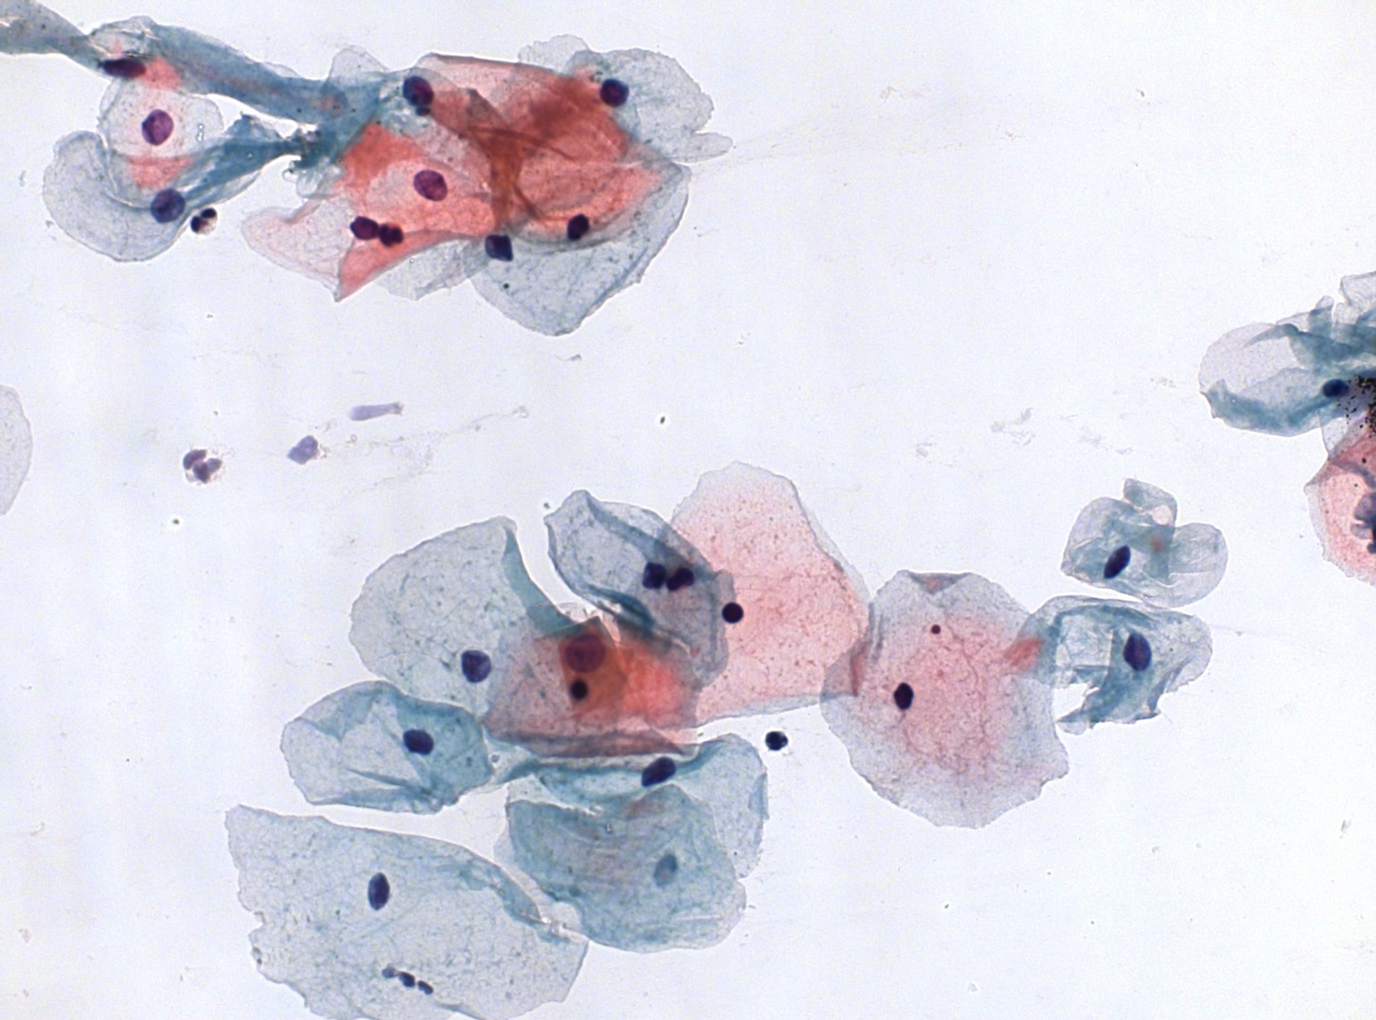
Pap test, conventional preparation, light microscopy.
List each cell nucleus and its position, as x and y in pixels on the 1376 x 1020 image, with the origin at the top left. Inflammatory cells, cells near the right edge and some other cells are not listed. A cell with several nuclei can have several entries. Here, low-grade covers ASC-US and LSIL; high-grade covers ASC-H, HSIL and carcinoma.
1. NILM: x=125, y=63
2. NILM: x=615, y=94
3. NILM: x=418, y=100
4. NILM: x=164, y=128
5. NILM: x=429, y=180
6. NILM: x=165, y=195
7. NILM: x=594, y=217
8. NILM: x=365, y=230
9. NILM: x=495, y=239
10. NILM: x=1118, y=559
11. NILM: x=657, y=570
12. NILM: x=739, y=614
13. NILM: x=580, y=644
14. NILM: x=467, y=668
15. NILM: x=1138, y=675
16. NILM: x=587, y=682
17. NILM: x=905, y=698
18. NILM: x=424, y=739
19. NILM: x=658, y=767
20. NILM: x=384, y=889
Listed nuclei by grade: 20 NILM.
Most severe finding listed: NILM.